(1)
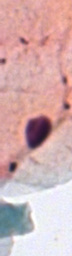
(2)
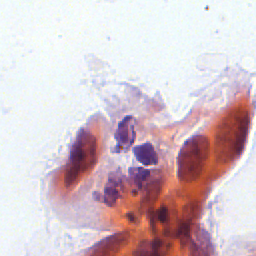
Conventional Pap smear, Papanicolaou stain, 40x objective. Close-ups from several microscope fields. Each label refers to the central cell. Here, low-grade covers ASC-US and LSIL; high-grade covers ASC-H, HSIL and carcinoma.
Image 1: negative (NILM)
Image 2: low-grade